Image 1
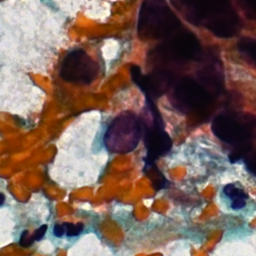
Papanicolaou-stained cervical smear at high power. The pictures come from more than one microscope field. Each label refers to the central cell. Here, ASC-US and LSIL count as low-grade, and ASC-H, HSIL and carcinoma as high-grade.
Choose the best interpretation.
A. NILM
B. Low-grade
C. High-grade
C. High-grade
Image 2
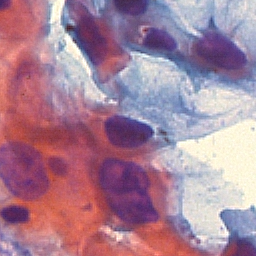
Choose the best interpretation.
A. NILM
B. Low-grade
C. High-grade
B. Low-grade
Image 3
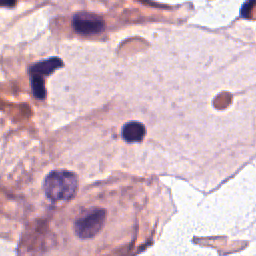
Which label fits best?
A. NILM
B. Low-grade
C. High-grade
A. NILM